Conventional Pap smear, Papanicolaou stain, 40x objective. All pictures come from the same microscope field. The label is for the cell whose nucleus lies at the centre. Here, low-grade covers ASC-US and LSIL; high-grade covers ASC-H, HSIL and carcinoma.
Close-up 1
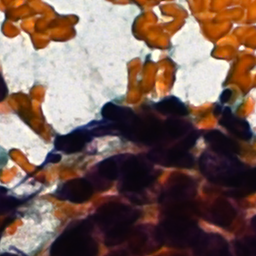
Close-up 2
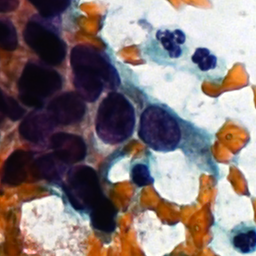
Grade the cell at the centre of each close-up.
Close-up 1: high-grade range, ASC-H to squamous cell carcinoma
Close-up 2: high-grade range, ASC-H to squamous cell carcinoma